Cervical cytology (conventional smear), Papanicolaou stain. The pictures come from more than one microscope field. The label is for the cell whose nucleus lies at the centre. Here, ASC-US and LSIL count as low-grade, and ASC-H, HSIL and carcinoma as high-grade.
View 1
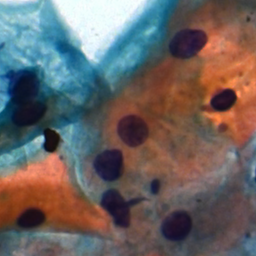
Negative (NILM).
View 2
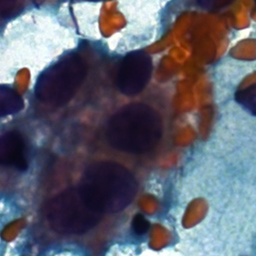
Seen here: high-grade.
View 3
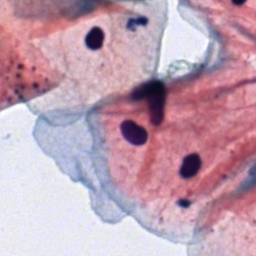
Interpretation: negative (NILM).